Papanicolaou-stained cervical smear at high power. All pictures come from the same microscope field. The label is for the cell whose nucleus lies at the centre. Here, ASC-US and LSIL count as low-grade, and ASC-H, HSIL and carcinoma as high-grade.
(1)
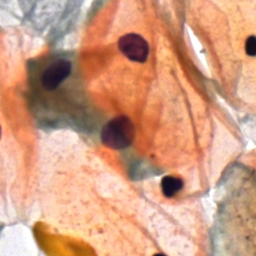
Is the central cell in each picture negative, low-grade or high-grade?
Read as NILM.
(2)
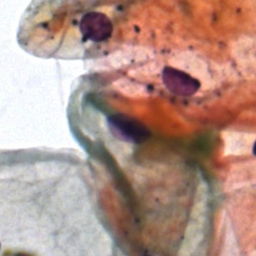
Read as NILM.
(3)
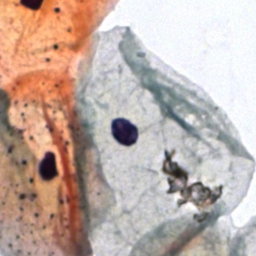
Read as NILM.
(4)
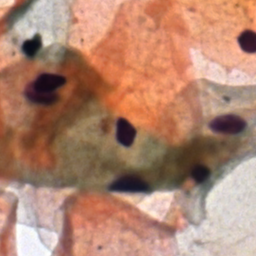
Read as NILM.
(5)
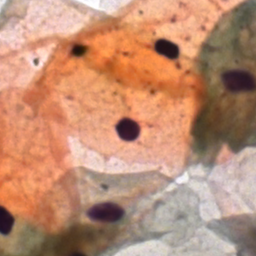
Classified as NILM.